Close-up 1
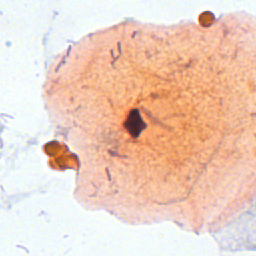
Conventional Pap smear, Papanicolaou stain, 40x objective.
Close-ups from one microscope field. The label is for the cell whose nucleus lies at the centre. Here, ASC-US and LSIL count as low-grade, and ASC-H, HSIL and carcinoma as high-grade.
Negative for intraepithelial lesion or malignancy (NILM).
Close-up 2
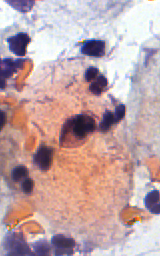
Read as negative for intraepithelial lesion or malignancy (NILM).
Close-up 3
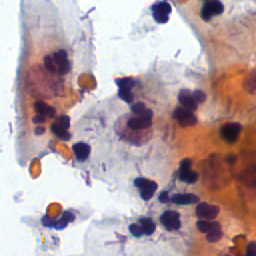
Read as negative for intraepithelial lesion or malignancy (NILM).
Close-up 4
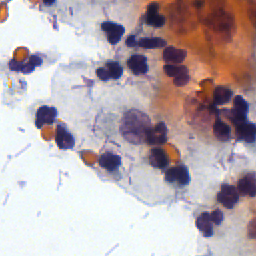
Seen here: negative for intraepithelial lesion or malignancy (NILM).